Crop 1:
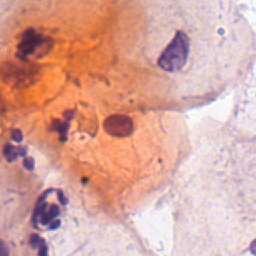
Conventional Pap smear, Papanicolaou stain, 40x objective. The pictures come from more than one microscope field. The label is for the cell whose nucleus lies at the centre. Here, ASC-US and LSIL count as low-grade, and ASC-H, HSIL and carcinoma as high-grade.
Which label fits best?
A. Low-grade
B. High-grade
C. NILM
C. NILM
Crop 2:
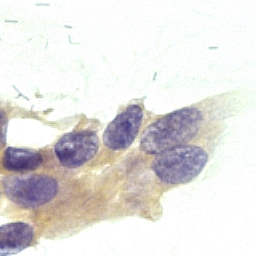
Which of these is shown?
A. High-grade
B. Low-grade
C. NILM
C. NILM
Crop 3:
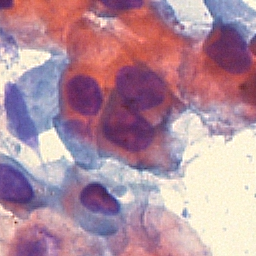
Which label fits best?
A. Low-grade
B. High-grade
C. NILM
A. Low-grade